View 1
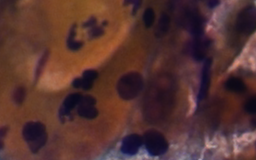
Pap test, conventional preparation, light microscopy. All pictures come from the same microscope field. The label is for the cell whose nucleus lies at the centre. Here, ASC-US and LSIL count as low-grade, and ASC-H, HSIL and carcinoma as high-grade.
Grade: NILM
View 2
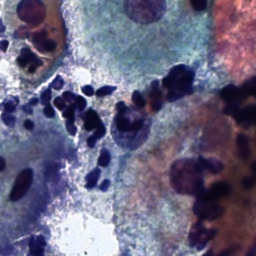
Grade: NILM
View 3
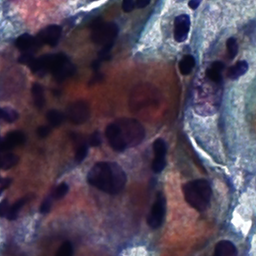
Grade: NILM
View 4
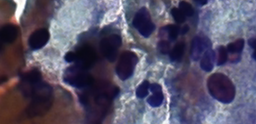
Grade: NILM
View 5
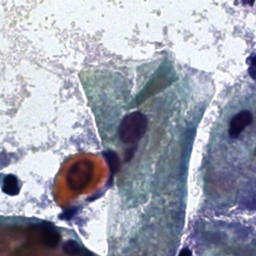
Grade: NILM
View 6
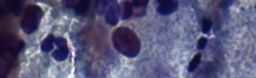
Grade: NILM
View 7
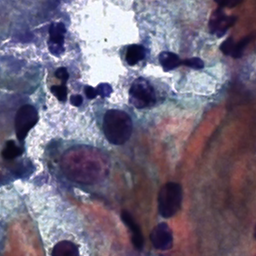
Grade: NILM
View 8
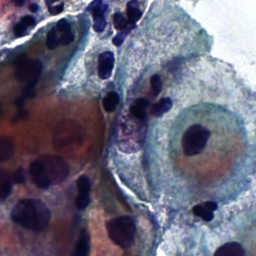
Grade: NILM